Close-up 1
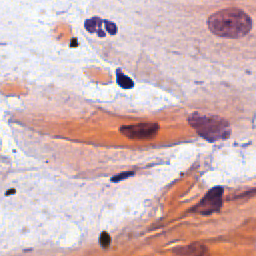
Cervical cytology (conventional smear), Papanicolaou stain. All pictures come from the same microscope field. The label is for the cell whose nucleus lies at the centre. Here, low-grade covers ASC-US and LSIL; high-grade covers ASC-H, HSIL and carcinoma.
Seen here: NILM.
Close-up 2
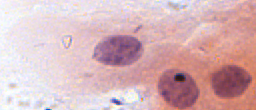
Seen here: NILM.
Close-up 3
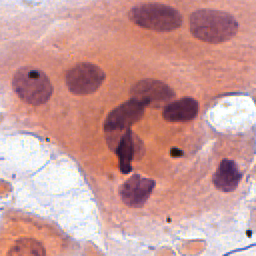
Classified as NILM.
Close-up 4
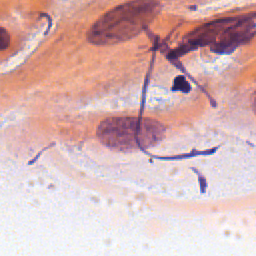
Interpretation: low-grade.
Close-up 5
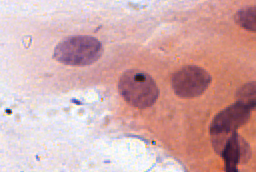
Interpretation: NILM.